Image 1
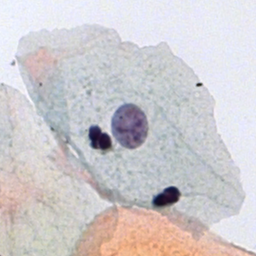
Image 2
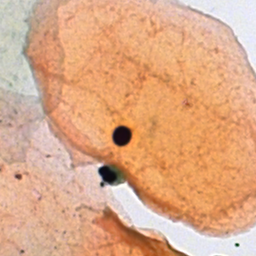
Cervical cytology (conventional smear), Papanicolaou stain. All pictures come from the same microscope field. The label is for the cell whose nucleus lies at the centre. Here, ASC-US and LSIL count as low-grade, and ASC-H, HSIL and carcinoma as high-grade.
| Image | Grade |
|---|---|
| 1 | negative (NILM) |
| 2 | negative (NILM) |